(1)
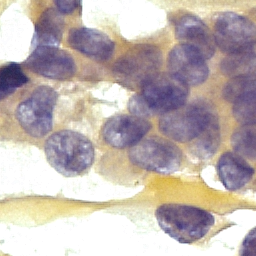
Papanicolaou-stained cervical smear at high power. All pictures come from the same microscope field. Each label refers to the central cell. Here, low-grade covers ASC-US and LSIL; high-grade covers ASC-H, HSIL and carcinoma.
Classified as negative for intraepithelial lesion or malignancy (NILM).
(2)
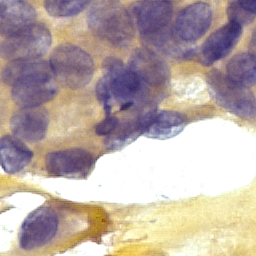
Interpretation: negative for intraepithelial lesion or malignancy (NILM).
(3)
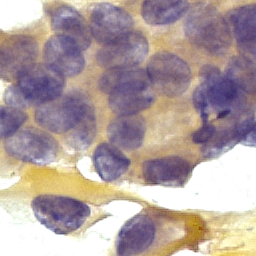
Read as negative for intraepithelial lesion or malignancy (NILM).
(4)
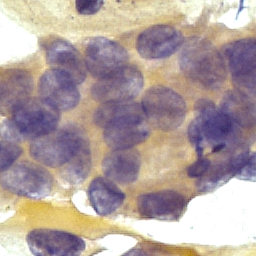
Read as negative for intraepithelial lesion or malignancy (NILM).
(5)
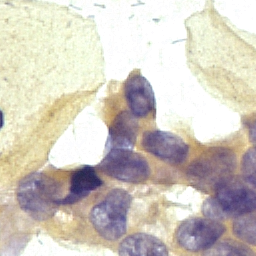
Negative for intraepithelial lesion or malignancy (NILM).
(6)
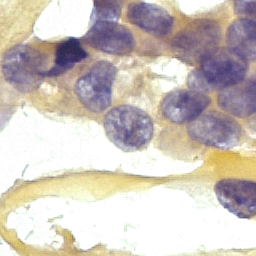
Read as negative for intraepithelial lesion or malignancy (NILM).
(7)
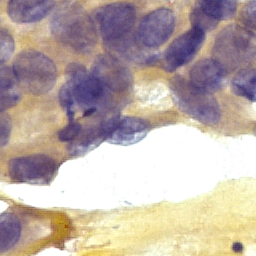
Seen here: negative for intraepithelial lesion or malignancy (NILM).
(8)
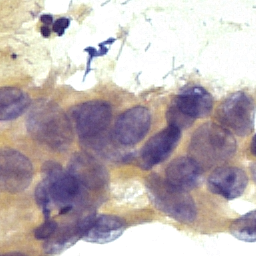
Interpretation: negative for intraepithelial lesion or malignancy (NILM).